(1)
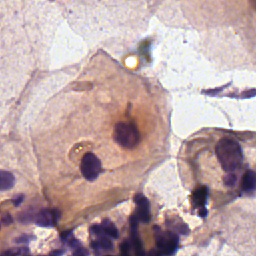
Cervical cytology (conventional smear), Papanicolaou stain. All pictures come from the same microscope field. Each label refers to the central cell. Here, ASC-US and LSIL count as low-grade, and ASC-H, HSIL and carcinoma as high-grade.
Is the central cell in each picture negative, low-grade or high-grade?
Classified as NILM.
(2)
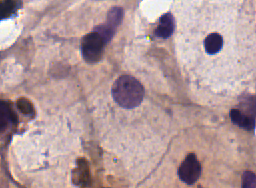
NILM.
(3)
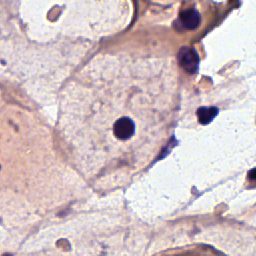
Read as NILM.
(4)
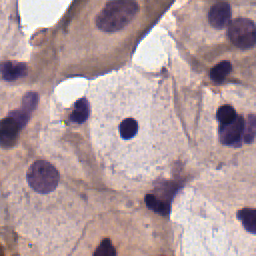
Interpretation: NILM.
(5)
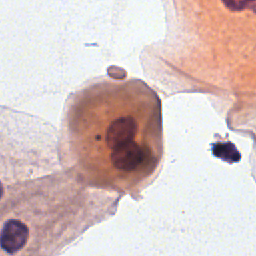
Interpretation: NILM.